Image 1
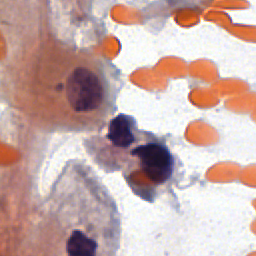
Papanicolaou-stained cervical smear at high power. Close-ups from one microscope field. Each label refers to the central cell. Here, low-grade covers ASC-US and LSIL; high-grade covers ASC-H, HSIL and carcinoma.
Classified as NILM.
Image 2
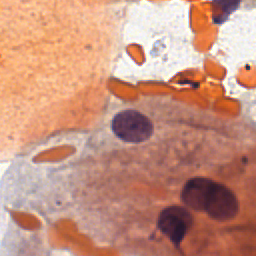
NILM.
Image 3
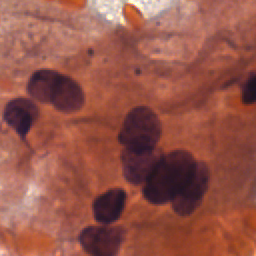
Classified as low-grade range, ASC-US to LSIL.
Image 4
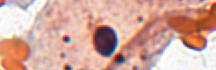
Classified as NILM.
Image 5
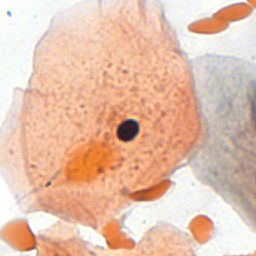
NILM.
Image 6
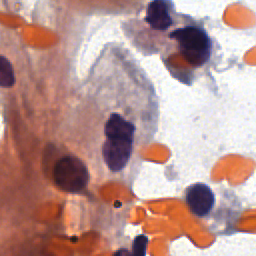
NILM.
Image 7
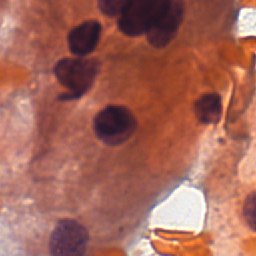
Interpretation: NILM.
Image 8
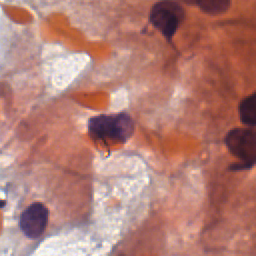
Seen here: NILM.